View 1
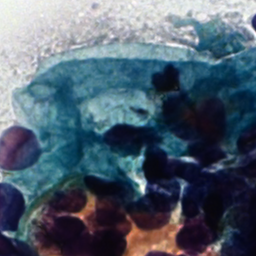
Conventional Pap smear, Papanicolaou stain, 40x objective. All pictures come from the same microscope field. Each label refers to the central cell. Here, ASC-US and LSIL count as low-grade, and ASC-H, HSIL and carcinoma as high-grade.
Grade: high-grade range, ASC-H to squamous cell carcinoma
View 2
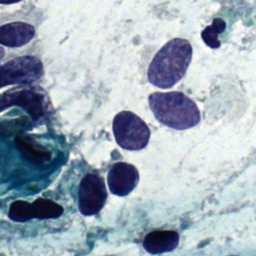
Grade: high-grade range, ASC-H to squamous cell carcinoma
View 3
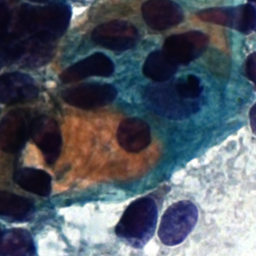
Grade: high-grade range, ASC-H to squamous cell carcinoma
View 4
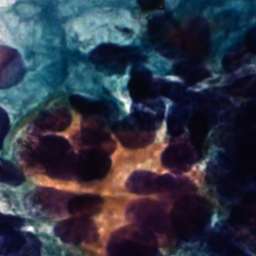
Grade: high-grade range, ASC-H to squamous cell carcinoma